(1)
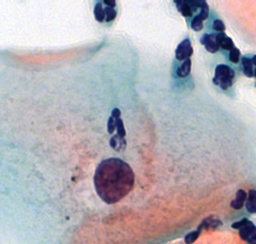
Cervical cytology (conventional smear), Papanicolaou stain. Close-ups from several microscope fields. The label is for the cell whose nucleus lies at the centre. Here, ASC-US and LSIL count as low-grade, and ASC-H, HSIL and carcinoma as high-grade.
Grade: NILM
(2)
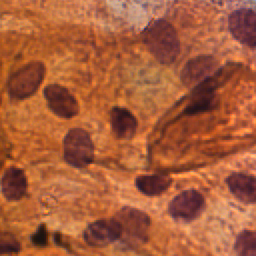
Grade: NILM
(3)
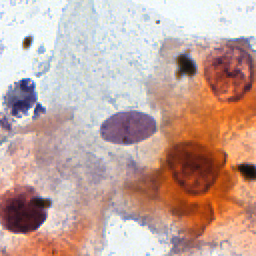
Grade: NILM